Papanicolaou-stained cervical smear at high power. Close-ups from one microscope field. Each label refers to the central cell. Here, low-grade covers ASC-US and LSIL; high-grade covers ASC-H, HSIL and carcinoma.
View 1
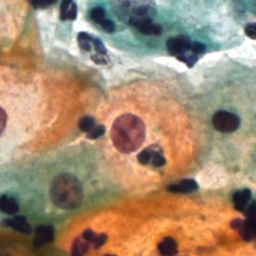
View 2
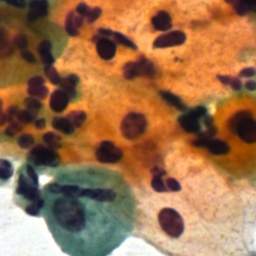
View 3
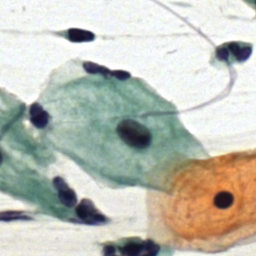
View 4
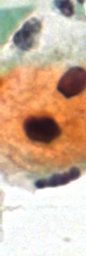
View 1: negative for intraepithelial lesion or malignancy (NILM)
View 2: negative for intraepithelial lesion or malignancy (NILM)
View 3: negative for intraepithelial lesion or malignancy (NILM)
View 4: negative for intraepithelial lesion or malignancy (NILM)